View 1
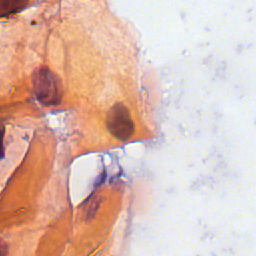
Cervical cytology (conventional smear), Papanicolaou stain.
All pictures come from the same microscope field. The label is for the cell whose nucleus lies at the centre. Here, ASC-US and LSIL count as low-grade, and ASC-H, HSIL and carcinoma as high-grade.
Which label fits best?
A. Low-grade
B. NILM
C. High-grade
B. NILM
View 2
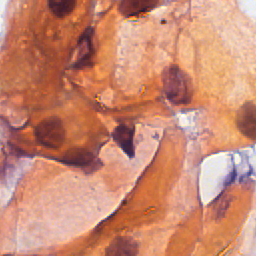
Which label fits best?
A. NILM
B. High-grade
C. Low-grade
A. NILM